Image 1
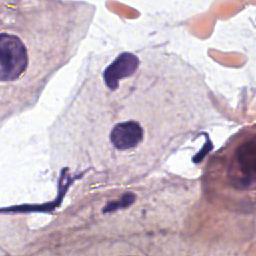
Cervical cytology (conventional smear), Papanicolaou stain.
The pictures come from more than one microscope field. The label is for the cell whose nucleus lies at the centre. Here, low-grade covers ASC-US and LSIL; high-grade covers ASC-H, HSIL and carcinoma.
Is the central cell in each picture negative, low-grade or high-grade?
Classified as negative for intraepithelial lesion or malignancy (NILM).
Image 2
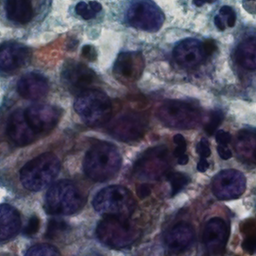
Read as high-grade squamous abnormality (ASC-H, HSIL or carcinoma).
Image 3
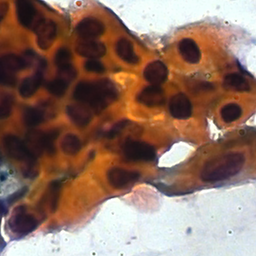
Classified as low-grade range, ASC-US to LSIL.